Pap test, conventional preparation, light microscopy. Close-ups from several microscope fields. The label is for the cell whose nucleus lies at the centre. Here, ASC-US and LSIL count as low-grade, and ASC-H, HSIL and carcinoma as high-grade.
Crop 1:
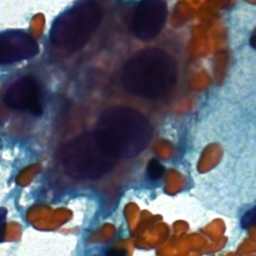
Grade: high-grade (ASC-H or worse)
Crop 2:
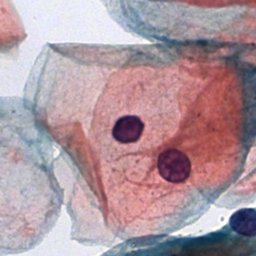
Grade: negative (NILM)
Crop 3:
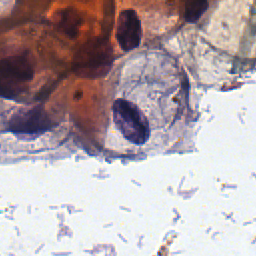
Grade: low-grade (ASC-US or LSIL)